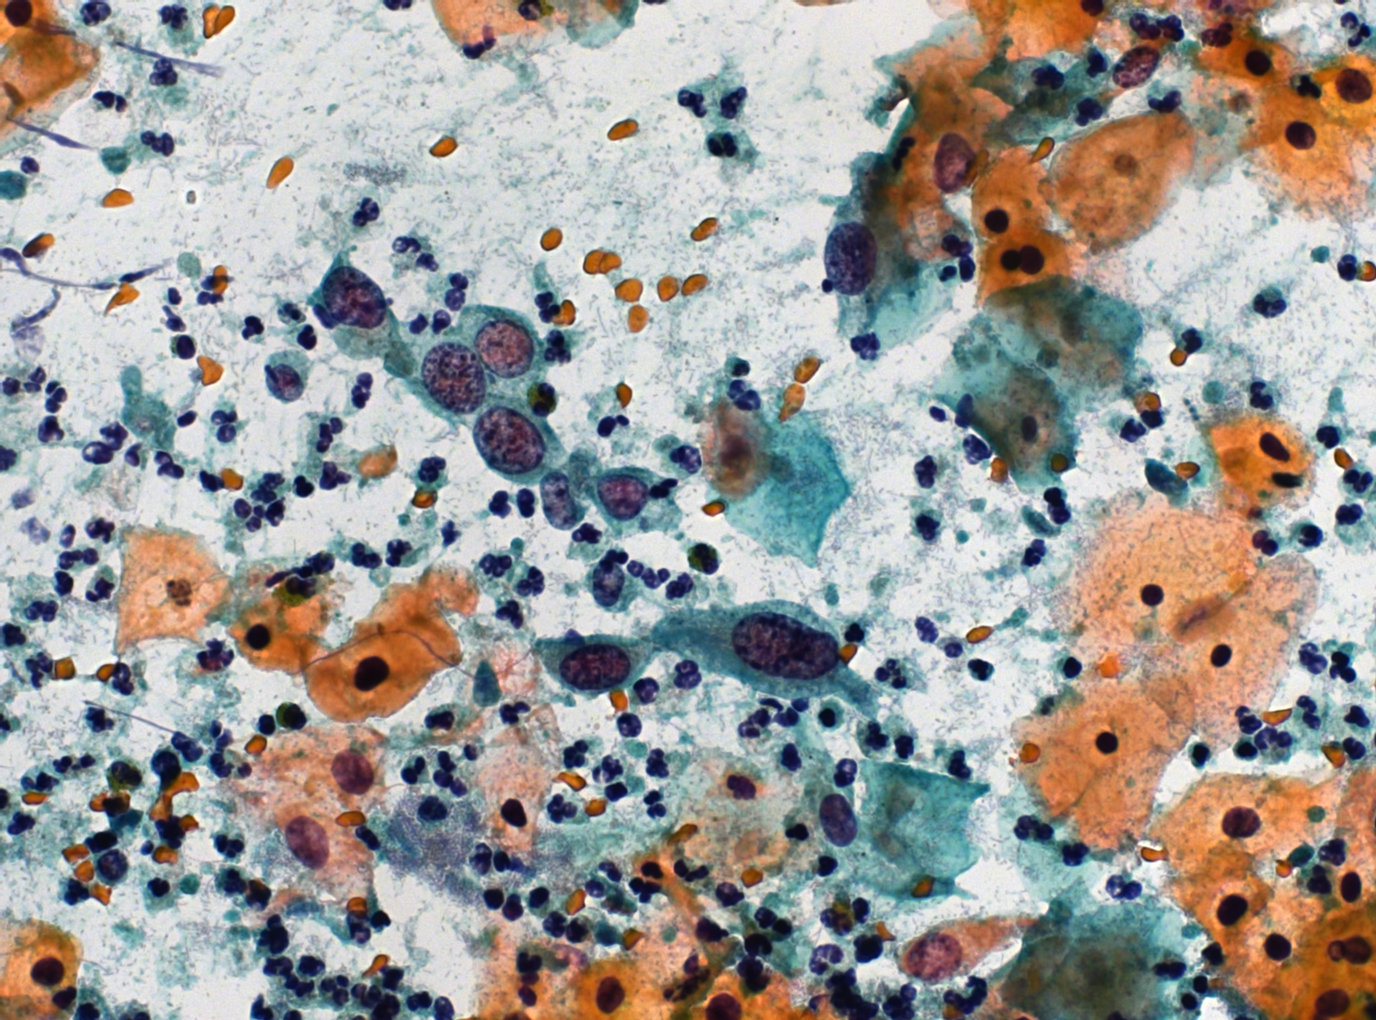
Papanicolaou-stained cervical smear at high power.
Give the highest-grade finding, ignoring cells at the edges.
High-grade squamous abnormality (ASC-H, HSIL or carcinoma).
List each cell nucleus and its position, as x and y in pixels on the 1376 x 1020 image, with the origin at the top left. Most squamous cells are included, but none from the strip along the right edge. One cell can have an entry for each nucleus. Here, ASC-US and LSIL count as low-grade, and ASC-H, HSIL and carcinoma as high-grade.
High-grade range, ASC-H to squamous cell carcinoma: x=1137, y=65; x=356, y=294; x=503, y=347; x=453, y=378; x=513, y=444; x=621, y=491; x=557, y=500; x=786, y=653; x=596, y=662; x=939, y=957
Atypical or low-grade squamous change (ASC-US or LSIL): x=20, y=12; x=1258, y=63; x=952, y=160; x=1000, y=216; x=853, y=252; x=1033, y=259; x=1011, y=262; x=257, y=635; x=374, y=673; x=354, y=771; x=516, y=813; x=1243, y=817; x=841, y=819; x=306, y=835; x=1234, y=908; x=614, y=990; x=724, y=1009
Negative (NILM): x=1030, y=428; x=1151, y=593; x=1224, y=653; x=1106, y=746; x=48, y=972
Listed nuclei by grade: 17 low-grade, 10 high-grade and 5 NILM.